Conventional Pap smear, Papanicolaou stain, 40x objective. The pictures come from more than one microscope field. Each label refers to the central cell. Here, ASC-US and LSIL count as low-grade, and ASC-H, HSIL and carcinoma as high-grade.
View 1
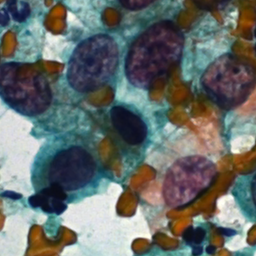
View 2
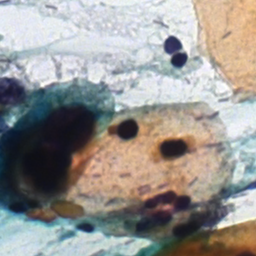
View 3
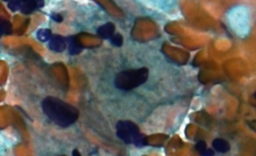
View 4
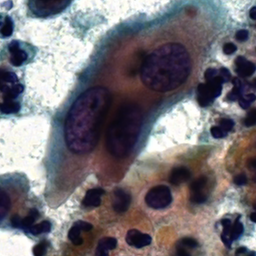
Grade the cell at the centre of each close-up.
View 1: high-grade squamous abnormality (ASC-H, HSIL or carcinoma)
View 2: NILM
View 3: NILM
View 4: high-grade squamous abnormality (ASC-H, HSIL or carcinoma)